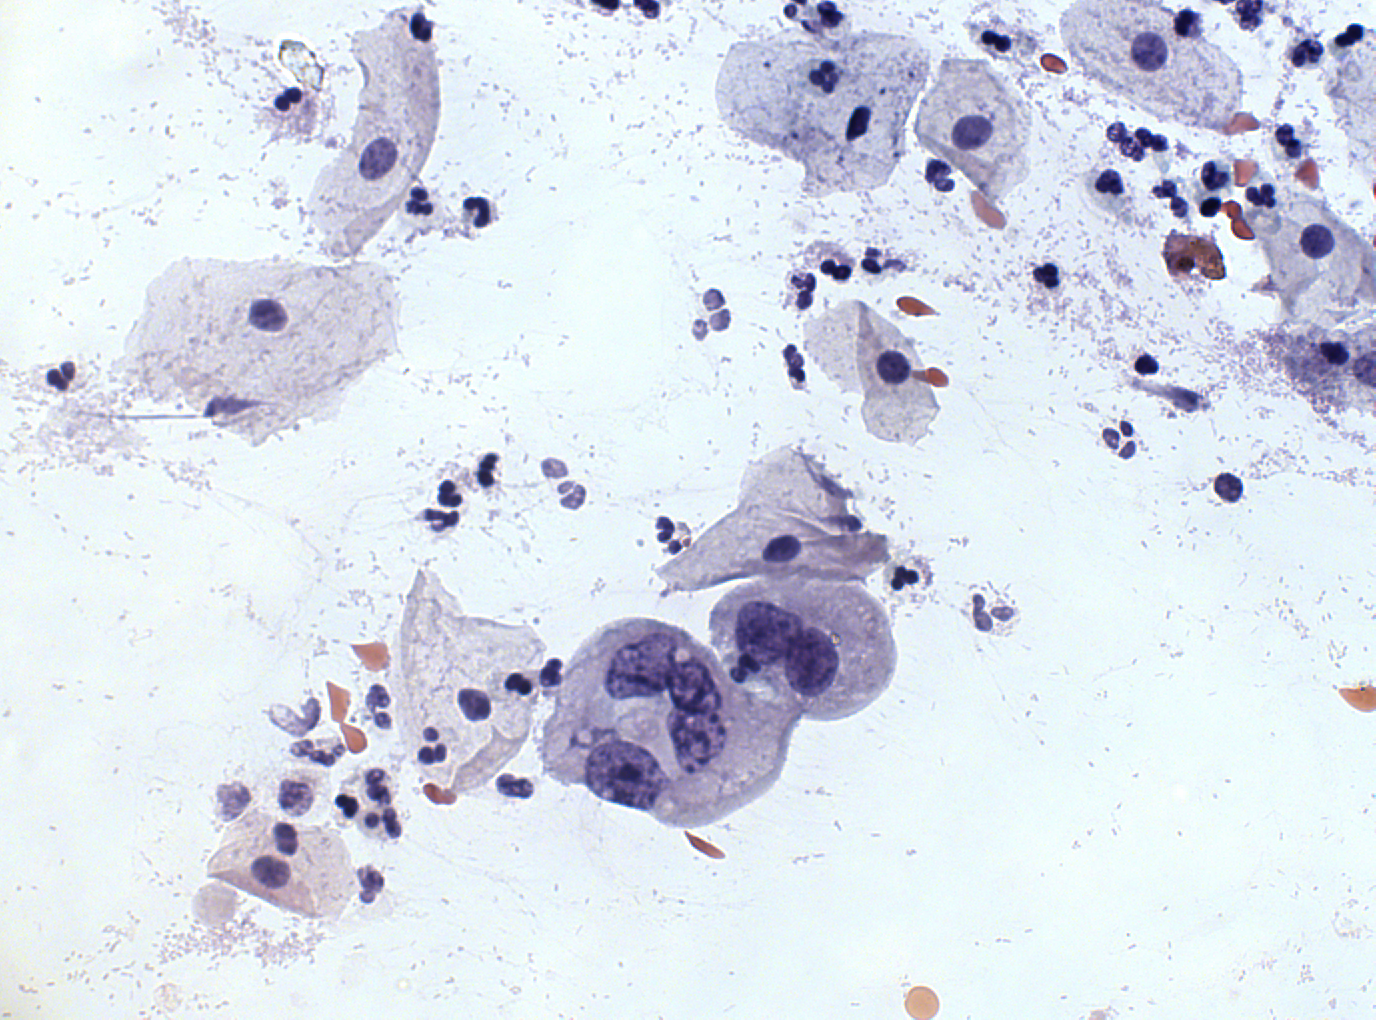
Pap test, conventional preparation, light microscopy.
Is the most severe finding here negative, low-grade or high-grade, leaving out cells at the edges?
Low-grade range, ASC-US to LSIL.
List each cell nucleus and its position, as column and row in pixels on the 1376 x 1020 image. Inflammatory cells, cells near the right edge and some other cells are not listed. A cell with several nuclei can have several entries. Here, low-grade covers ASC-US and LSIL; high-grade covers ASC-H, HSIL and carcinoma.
- column 1158, row 44: NILM
- column 855, row 121: NILM
- column 982, row 128: NILM
- column 380, row 146: NILM
- column 274, row 313: NILM
- column 899, row 370: NILM
- column 783, row 551: NILM
- column 765, row 634: low-grade
- column 633, row 668: low-grade
- column 822, row 669: low-grade
- column 699, row 698: low-grade
- column 474, row 703: NILM
- column 709, row 736: low-grade
- column 630, row 763: low-grade
- column 298, row 782: NILM
- column 269, row 871: NILM
Listed nuclei by grade: 10 NILM and 6 low-grade.